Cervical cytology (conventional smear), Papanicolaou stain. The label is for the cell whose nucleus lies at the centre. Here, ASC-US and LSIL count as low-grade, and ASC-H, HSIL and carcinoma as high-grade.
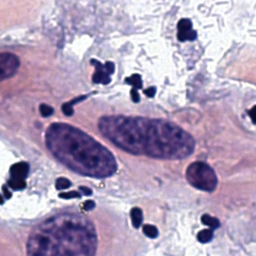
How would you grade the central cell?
Interpretation: low-grade range, ASC-US to LSIL.